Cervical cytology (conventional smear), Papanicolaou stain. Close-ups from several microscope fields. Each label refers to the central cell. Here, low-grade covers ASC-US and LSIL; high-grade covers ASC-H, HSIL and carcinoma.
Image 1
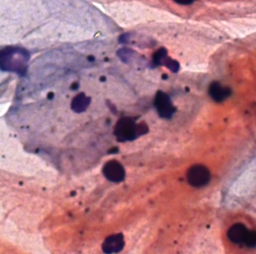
{"grade": "NILM"}
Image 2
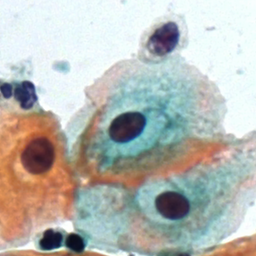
{"grade": "NILM"}
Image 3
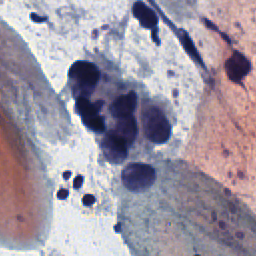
{"grade": "NILM"}
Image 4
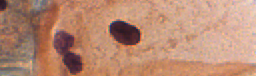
{"grade": "NILM"}